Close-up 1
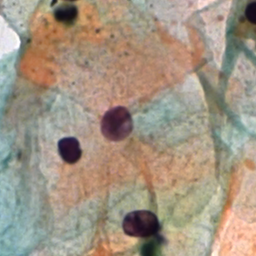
Conventional Pap smear, Papanicolaou stain, 40x objective.
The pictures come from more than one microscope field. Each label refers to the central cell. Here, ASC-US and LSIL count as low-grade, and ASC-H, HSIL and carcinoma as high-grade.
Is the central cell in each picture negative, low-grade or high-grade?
Negative (NILM).
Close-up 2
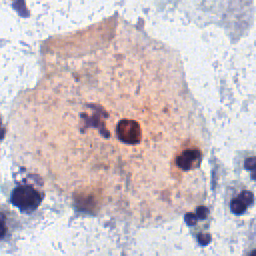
Seen here: negative (NILM).
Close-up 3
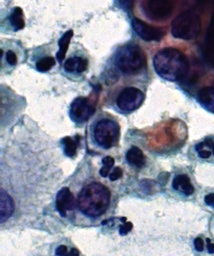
Classified as high-grade.
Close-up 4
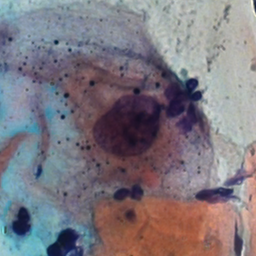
Classified as low-grade (ASC-US or LSIL).
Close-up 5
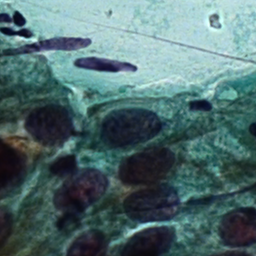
Seen here: high-grade.
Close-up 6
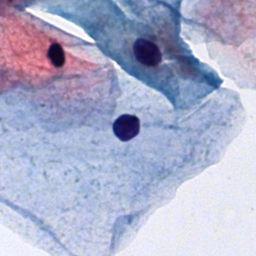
Classified as negative (NILM).